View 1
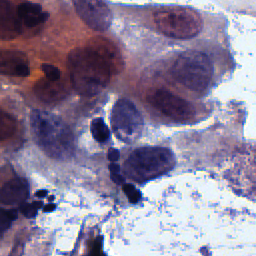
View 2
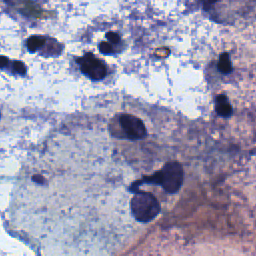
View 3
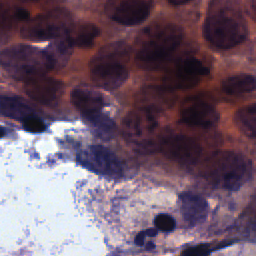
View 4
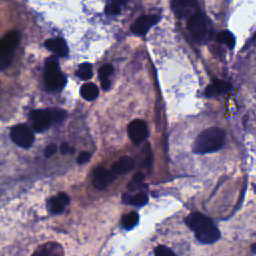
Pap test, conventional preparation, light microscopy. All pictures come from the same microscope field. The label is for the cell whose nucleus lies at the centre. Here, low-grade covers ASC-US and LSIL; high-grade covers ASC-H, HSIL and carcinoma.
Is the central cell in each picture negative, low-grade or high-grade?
View 1: high-grade range, ASC-H to squamous cell carcinoma
View 2: NILM
View 3: high-grade range, ASC-H to squamous cell carcinoma
View 4: NILM